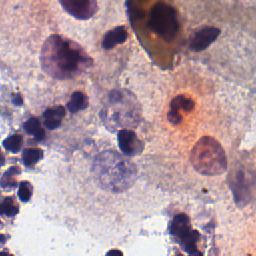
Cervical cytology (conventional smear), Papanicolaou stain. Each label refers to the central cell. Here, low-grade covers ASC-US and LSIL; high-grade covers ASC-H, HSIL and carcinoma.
NILM.